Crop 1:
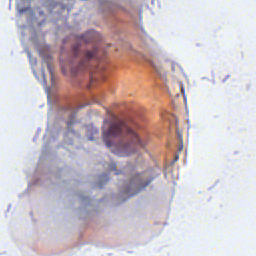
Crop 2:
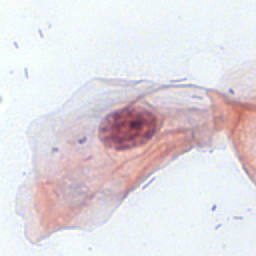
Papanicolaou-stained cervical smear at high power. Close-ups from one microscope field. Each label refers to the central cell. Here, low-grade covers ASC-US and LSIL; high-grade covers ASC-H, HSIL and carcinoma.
Crop 1: atypical or low-grade squamous change (ASC-US or LSIL)
Crop 2: atypical or low-grade squamous change (ASC-US or LSIL)